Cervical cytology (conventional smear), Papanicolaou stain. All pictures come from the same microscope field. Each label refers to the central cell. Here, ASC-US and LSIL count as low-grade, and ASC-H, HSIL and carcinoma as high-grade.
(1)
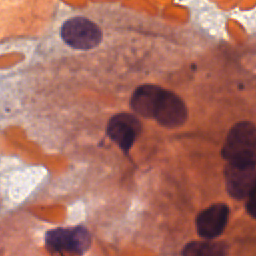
Grade: negative for intraepithelial lesion or malignancy (NILM)
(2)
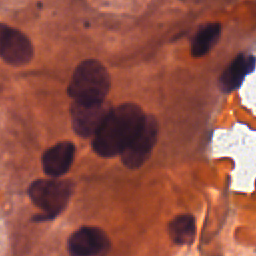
Grade: low-grade
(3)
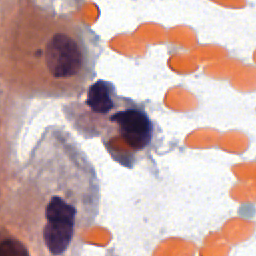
Grade: negative for intraepithelial lesion or malignancy (NILM)
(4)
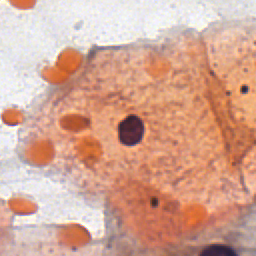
Grade: negative for intraepithelial lesion or malignancy (NILM)